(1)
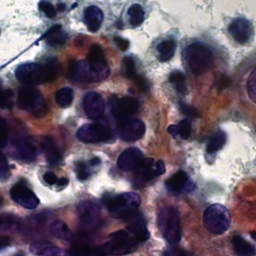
Papanicolaou-stained cervical smear at high power.
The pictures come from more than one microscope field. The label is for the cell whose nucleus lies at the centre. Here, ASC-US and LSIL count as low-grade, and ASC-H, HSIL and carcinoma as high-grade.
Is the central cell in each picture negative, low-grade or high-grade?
Interpretation: high-grade.
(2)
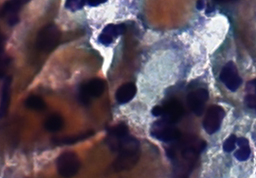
Read as negative (NILM).
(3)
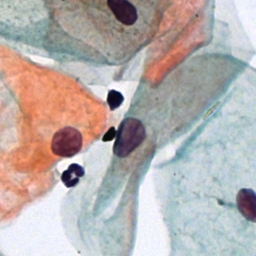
Interpretation: negative (NILM).
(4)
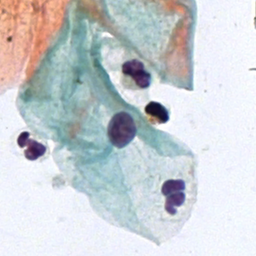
Interpretation: negative (NILM).
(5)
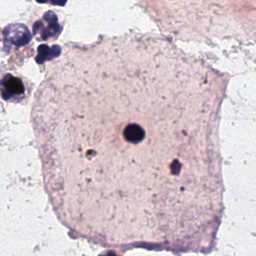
Seen here: negative (NILM).